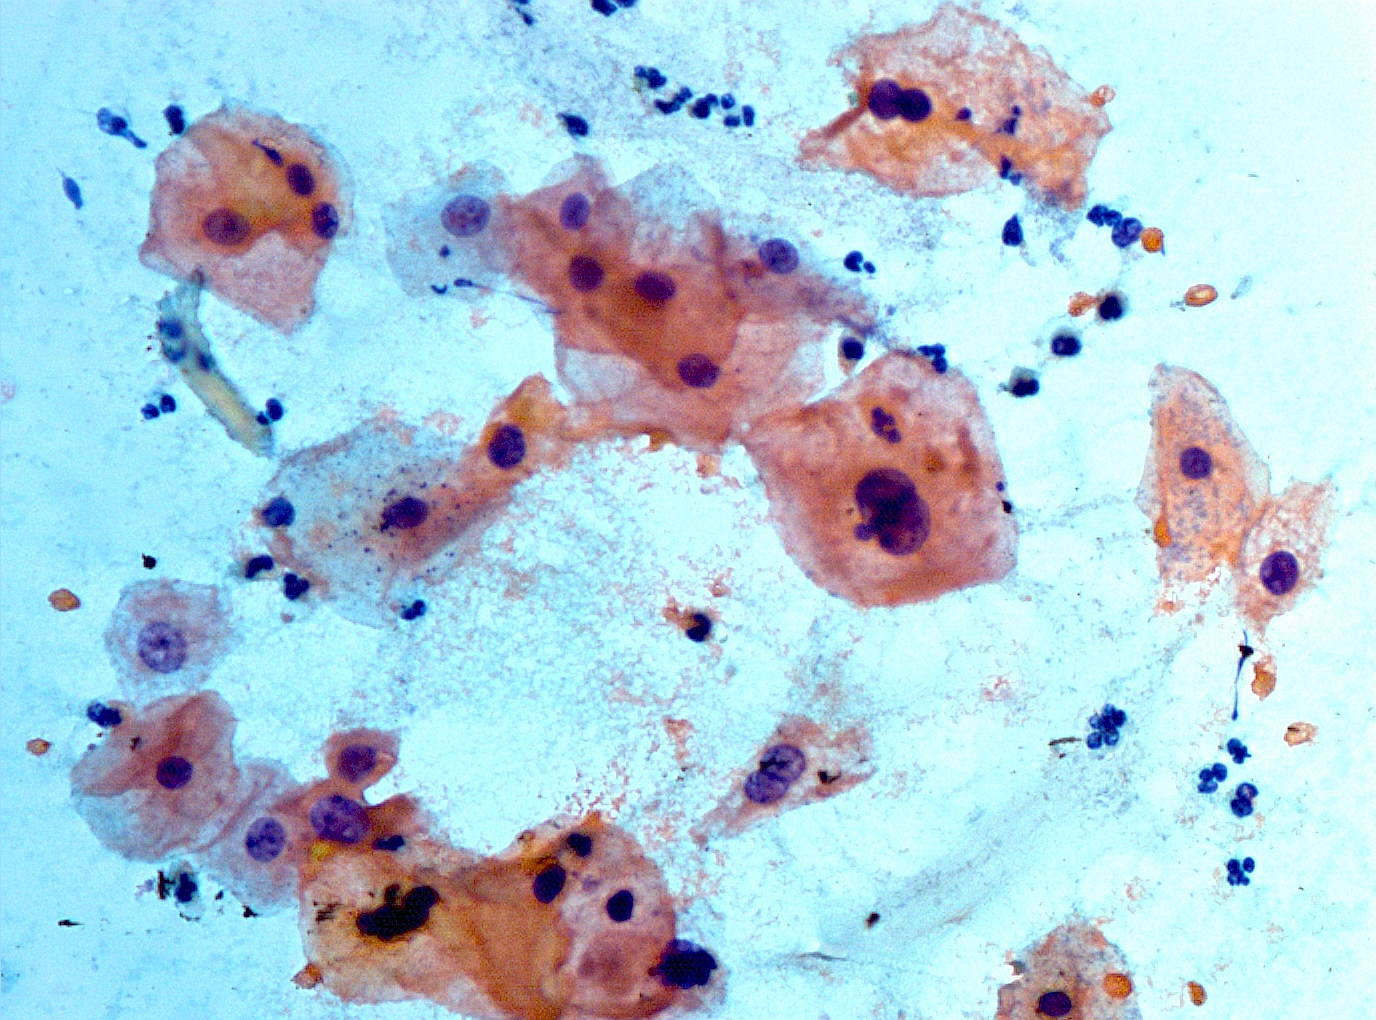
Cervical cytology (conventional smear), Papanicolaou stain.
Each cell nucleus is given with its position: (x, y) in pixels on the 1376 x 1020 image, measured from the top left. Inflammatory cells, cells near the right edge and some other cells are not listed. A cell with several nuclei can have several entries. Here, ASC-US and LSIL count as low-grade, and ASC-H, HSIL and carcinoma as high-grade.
- (884, 99): low-grade
- (916, 102): low-grade
- (304, 176): NILM
- (570, 210): NILM
- (469, 215): NILM
- (326, 222): NILM
- (225, 227): NILM
- (774, 250): NILM
- (582, 267): NILM
- (652, 279): NILM
- (706, 320): NILM
- (698, 368): NILM
- (508, 447): low-grade
- (1198, 466): NILM
- (881, 494): low-grade
- (408, 510): NILM
- (906, 515): low-grade
- (164, 643): low-grade
- (356, 755): NILM
- (784, 762): low-grade
- (172, 770): NILM
- (762, 787): low-grade
- (338, 819): low-grade
- (265, 840): NILM
- (548, 883): low-grade
- (618, 898): low-grade
- (398, 915): low-grade
- (1053, 1000): NILM
Listed nuclei by grade: 16 NILM and 12 low-grade.
Highest grade among these cells: atypical or low-grade squamous change (ASC-US or LSIL).